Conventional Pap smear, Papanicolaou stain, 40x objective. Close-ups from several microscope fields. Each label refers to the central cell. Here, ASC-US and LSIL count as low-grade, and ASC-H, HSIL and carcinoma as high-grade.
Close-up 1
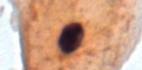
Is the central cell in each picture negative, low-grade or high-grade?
Interpretation: negative (NILM).
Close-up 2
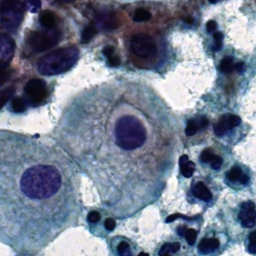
Interpretation: atypical or low-grade squamous change (ASC-US or LSIL).
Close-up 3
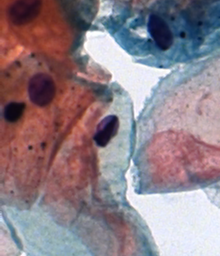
Read as negative (NILM).
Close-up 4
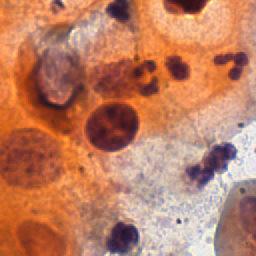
Atypical or low-grade squamous change (ASC-US or LSIL).
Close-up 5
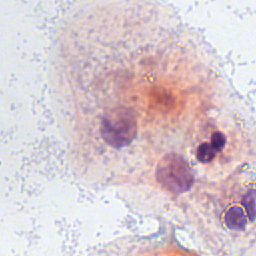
Read as negative (NILM).
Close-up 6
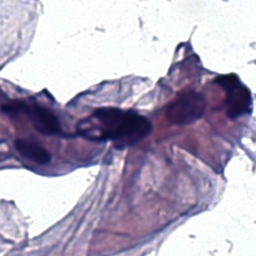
Seen here: negative (NILM).
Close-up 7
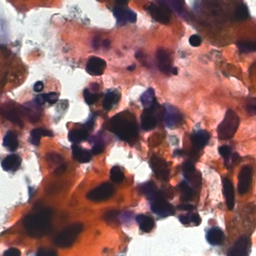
Interpretation: high-grade (ASC-H or worse).
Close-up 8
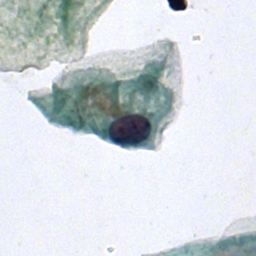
Seen here: negative (NILM).